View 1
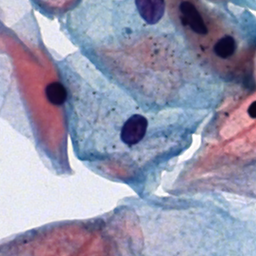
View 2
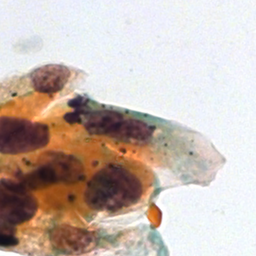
Cervical cytology (conventional smear), Papanicolaou stain.
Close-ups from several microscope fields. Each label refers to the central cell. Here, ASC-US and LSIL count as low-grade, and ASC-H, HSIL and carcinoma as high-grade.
View 1: NILM
View 2: high-grade range, ASC-H to squamous cell carcinoma